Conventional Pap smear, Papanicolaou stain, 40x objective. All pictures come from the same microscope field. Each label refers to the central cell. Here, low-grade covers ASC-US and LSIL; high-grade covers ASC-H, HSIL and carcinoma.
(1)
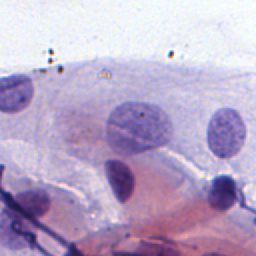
Grade: low-grade (ASC-US or LSIL)
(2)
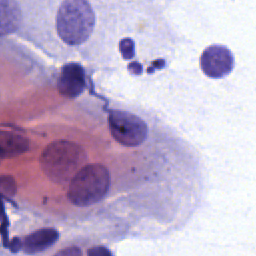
Grade: negative (NILM)
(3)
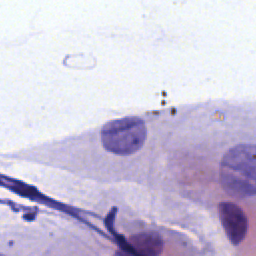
Grade: negative (NILM)
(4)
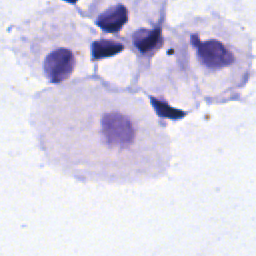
Grade: negative (NILM)
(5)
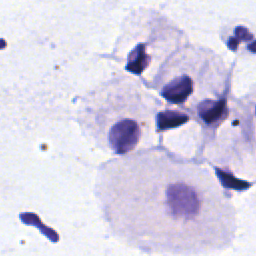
Grade: negative (NILM)